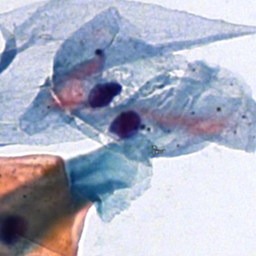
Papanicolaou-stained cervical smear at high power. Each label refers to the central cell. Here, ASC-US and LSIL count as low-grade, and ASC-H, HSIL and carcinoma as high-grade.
Grade: NILM